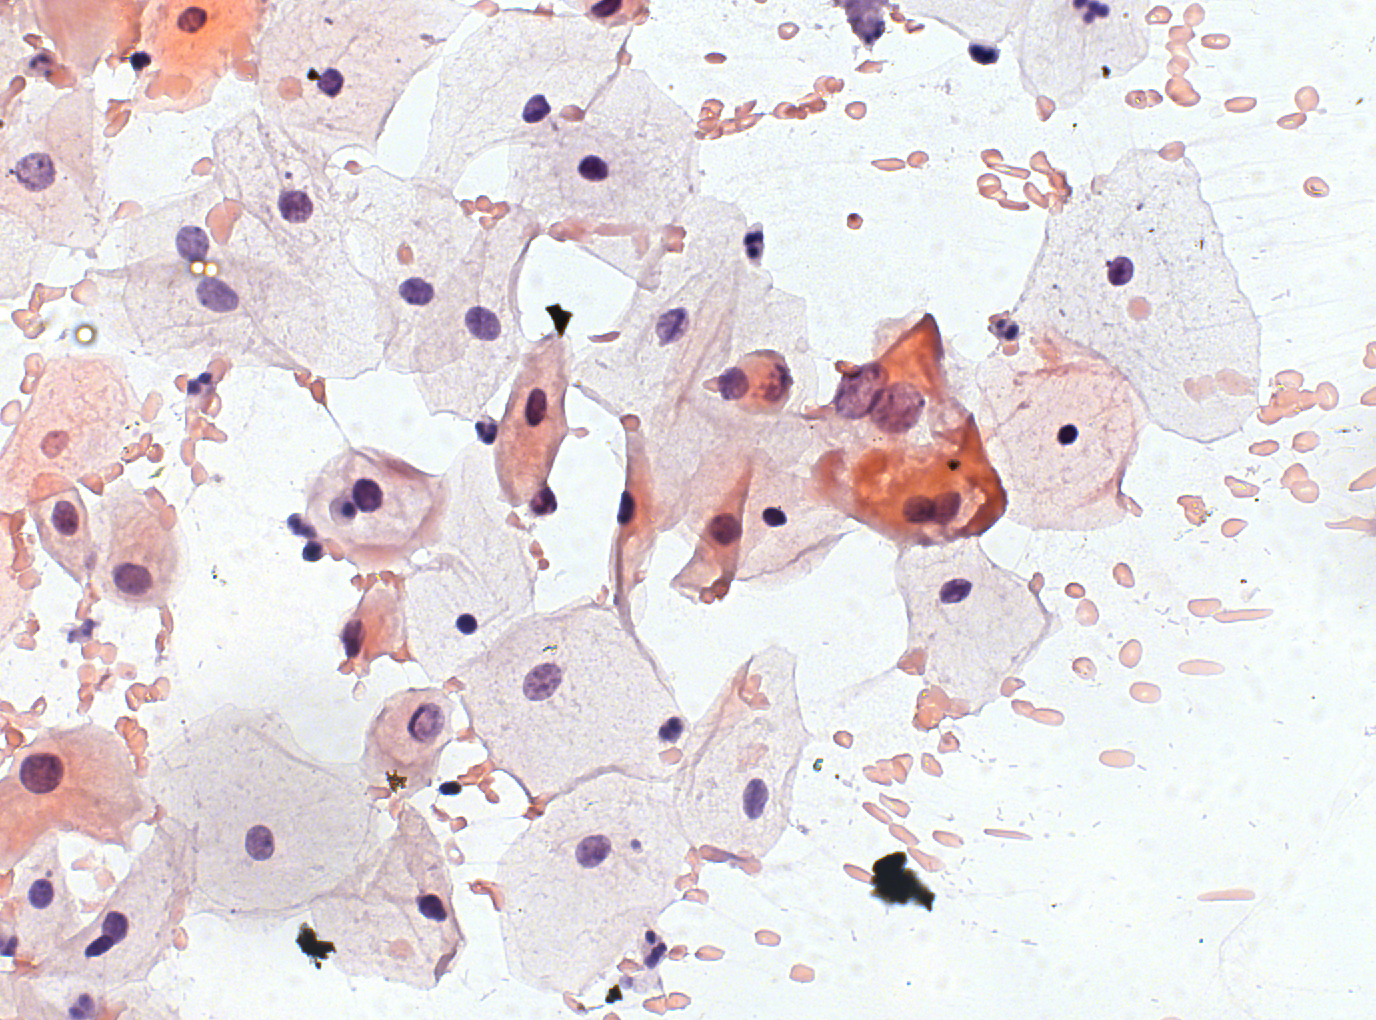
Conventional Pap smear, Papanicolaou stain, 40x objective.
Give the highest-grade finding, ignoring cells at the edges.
Low-grade (ASC-US or LSIL).
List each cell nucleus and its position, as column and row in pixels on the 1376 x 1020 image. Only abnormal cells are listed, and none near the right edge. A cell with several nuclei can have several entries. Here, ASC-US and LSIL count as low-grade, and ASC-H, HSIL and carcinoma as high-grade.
Low-grade range, ASC-US to LSIL: column 862, row 385; column 908, row 402; column 370, row 492; column 952, row 508; column 919, row 511; column 427, row 723; column 40, row 774